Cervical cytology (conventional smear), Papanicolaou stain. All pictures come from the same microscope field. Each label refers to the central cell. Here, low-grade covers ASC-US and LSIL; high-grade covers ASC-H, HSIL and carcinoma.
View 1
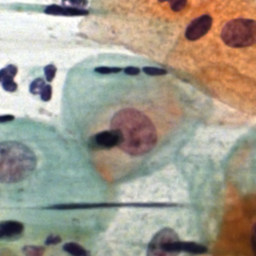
Read as atypical or low-grade squamous change (ASC-US or LSIL).
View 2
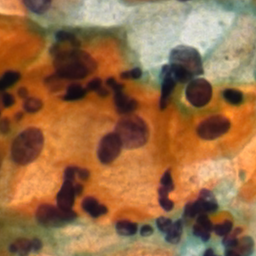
Seen here: negative (NILM).
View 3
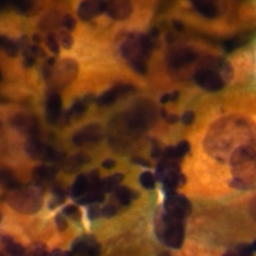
Negative (NILM).
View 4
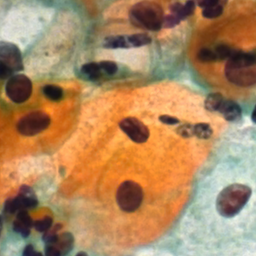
Negative (NILM).
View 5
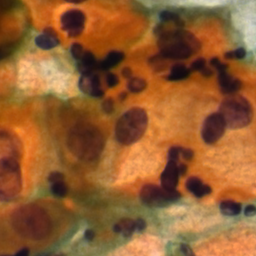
Read as negative (NILM).